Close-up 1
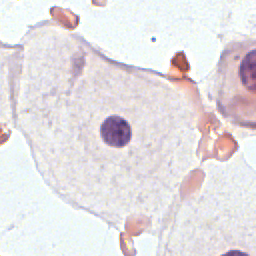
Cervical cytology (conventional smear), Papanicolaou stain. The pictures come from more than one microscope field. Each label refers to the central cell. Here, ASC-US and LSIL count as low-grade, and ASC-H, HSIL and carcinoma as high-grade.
Grade: negative (NILM)
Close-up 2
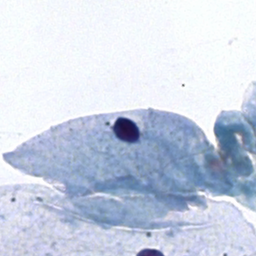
Grade: negative (NILM)
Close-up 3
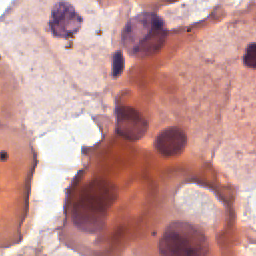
Grade: negative (NILM)